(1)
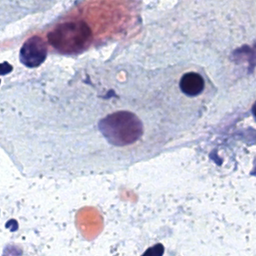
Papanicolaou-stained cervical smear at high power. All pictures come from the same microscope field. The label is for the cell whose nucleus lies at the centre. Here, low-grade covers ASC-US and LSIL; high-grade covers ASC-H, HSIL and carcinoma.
{"grade": "NILM"}
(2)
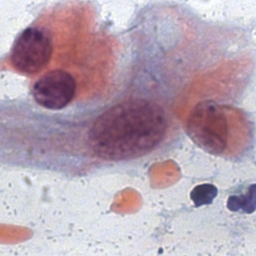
{"grade": "low-grade"}
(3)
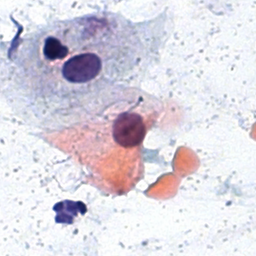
{"grade": "NILM"}